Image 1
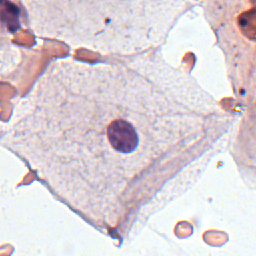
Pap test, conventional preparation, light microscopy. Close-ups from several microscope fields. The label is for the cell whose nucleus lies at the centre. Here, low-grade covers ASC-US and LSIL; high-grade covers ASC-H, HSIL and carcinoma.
Read as negative (NILM).
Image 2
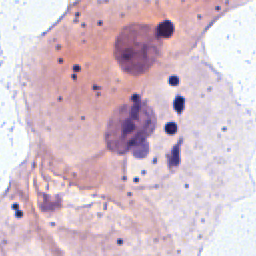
Read as low-grade (ASC-US or LSIL).
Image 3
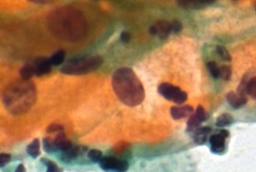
Seen here: negative (NILM).
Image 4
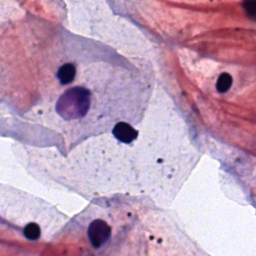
Interpretation: negative (NILM).
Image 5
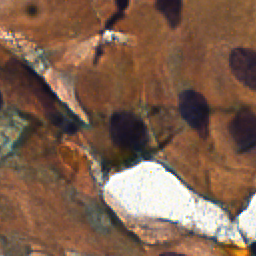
Low-grade (ASC-US or LSIL).